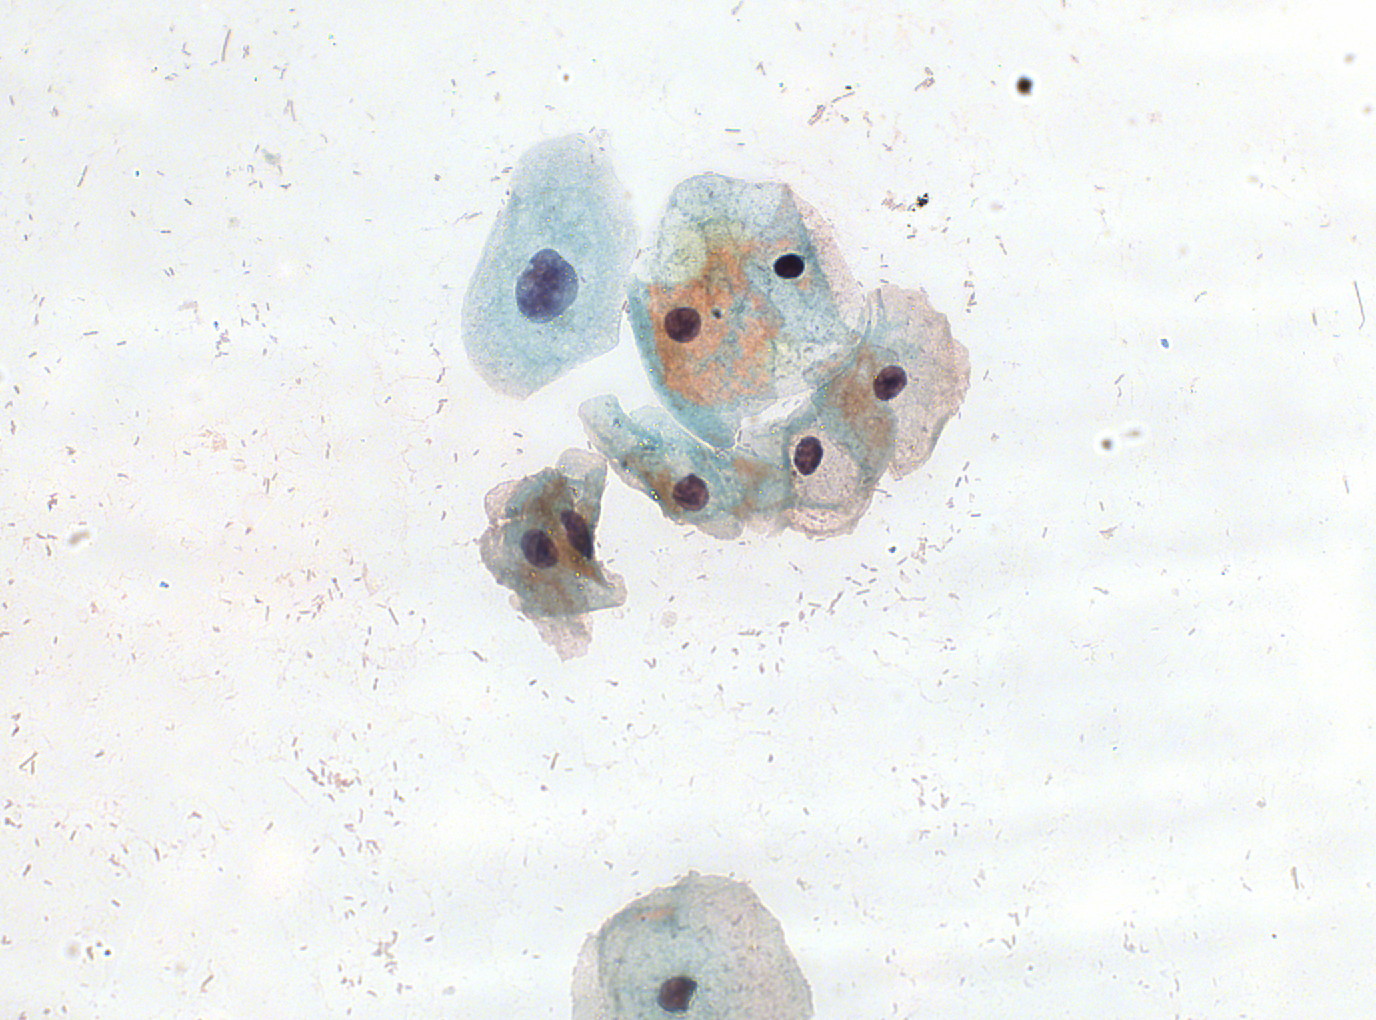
Conventional Pap smear, Papanicolaou stain, 40x objective.
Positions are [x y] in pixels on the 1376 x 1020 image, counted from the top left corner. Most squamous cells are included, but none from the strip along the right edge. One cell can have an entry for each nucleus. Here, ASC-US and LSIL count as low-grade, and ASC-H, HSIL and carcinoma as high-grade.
Low-grade (ASC-US or LSIL): [548 287]
NILM: [788 268]; [692 319]; [894 384]; [812 454]; [692 493]; [582 532]; [538 550]; [674 989]
Listed nuclei by grade: 8 NILM and 1 low-grade.
Highest grade among these cells: atypical or low-grade squamous change (ASC-US or LSIL).